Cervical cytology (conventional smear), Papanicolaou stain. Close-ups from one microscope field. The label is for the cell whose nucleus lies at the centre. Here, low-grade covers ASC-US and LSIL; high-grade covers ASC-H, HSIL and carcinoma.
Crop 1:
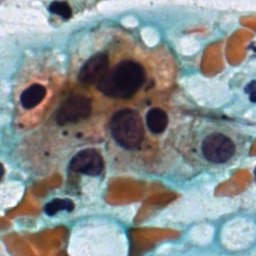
Interpretation: high-grade (ASC-H or worse).
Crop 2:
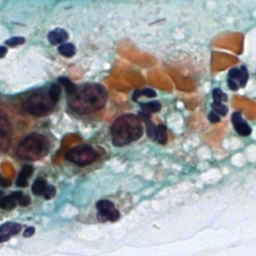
Read as high-grade (ASC-H or worse).